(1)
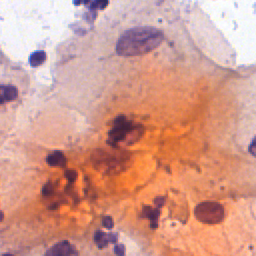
Conventional Pap smear, Papanicolaou stain, 40x objective.
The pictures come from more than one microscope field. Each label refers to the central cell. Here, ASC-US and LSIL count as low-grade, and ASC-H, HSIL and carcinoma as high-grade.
{"grade": "NILM"}
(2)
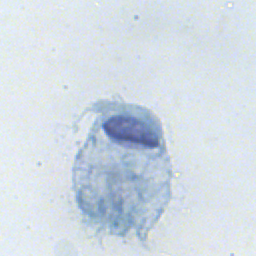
{"grade": "NILM"}
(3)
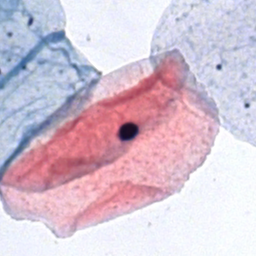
{"grade": "NILM"}
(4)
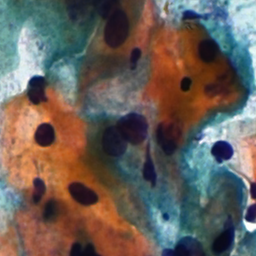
{"grade": "NILM"}
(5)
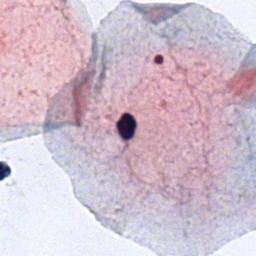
{"grade": "NILM"}
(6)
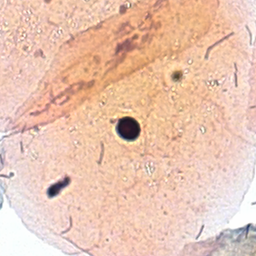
{"grade": "NILM"}